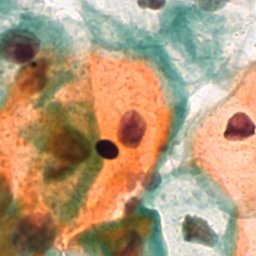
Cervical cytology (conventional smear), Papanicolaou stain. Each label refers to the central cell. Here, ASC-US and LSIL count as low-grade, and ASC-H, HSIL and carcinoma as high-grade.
Interpretation: negative for intraepithelial lesion or malignancy (NILM).